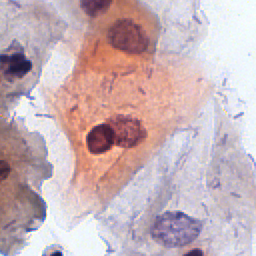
Conventional Pap smear, Papanicolaou stain, 40x objective.
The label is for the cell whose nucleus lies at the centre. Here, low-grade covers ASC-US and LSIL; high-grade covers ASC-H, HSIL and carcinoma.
Seen here: low-grade.